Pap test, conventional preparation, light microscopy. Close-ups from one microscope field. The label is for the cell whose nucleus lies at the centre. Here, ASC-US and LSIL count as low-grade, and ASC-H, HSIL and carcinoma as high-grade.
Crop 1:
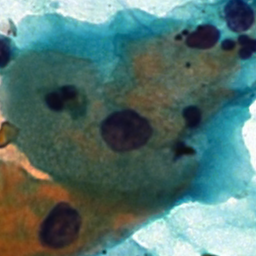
Seen here: low-grade range, ASC-US to LSIL.
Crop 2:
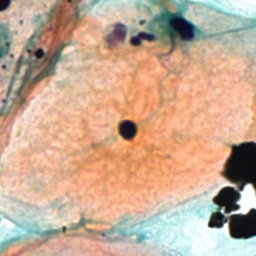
NILM.
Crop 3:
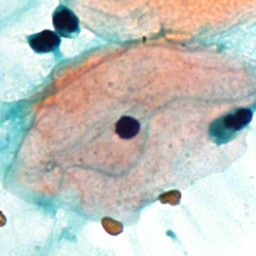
Read as NILM.
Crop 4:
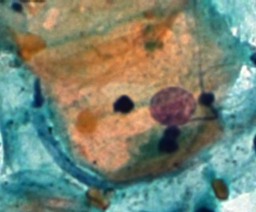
NILM.